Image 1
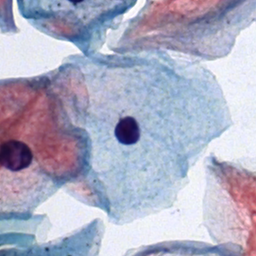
Papanicolaou-stained cervical smear at high power.
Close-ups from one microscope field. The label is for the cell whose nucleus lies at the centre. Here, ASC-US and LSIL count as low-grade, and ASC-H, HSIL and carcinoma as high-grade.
{"grade": "NILM"}
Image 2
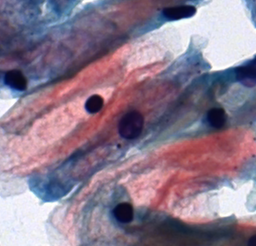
{"grade": "NILM"}
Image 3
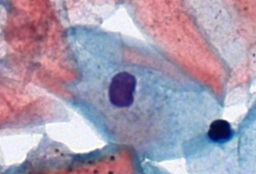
{"grade": "NILM"}